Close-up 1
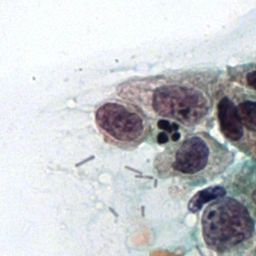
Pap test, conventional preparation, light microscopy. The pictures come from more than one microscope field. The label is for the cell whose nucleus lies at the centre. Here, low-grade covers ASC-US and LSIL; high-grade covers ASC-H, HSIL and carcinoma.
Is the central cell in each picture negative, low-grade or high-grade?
High-grade.
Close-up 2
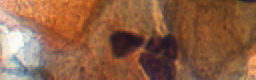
Read as negative for intraepithelial lesion or malignancy (NILM).